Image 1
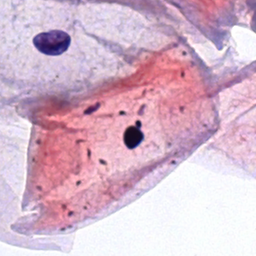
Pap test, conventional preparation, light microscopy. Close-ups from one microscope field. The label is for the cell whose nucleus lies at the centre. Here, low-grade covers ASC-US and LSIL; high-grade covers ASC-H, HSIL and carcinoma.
Seen here: negative for intraepithelial lesion or malignancy (NILM).
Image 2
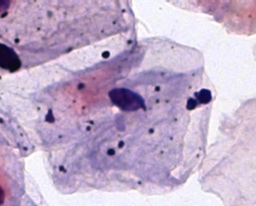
Negative for intraepithelial lesion or malignancy (NILM).
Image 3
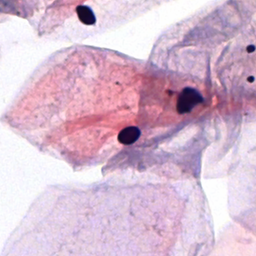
Negative for intraepithelial lesion or malignancy (NILM).
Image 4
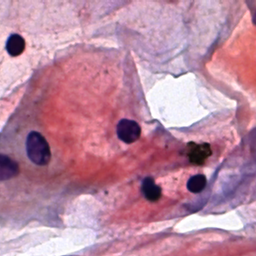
Interpretation: negative for intraepithelial lesion or malignancy (NILM).